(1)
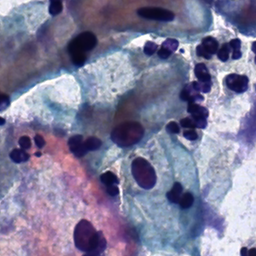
Conventional Pap smear, Papanicolaou stain, 40x objective.
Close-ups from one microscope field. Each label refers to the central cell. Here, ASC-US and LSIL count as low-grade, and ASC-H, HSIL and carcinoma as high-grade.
{"grade": "NILM"}
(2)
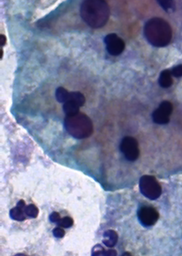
{"grade": "NILM"}
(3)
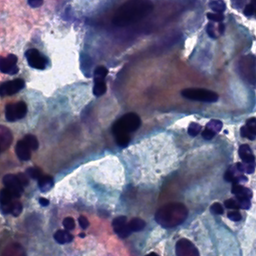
{"grade": "NILM"}
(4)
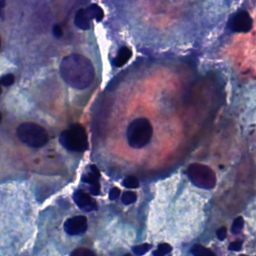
{"grade": "NILM"}